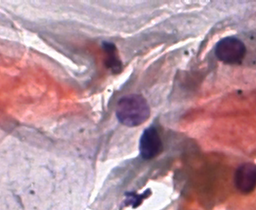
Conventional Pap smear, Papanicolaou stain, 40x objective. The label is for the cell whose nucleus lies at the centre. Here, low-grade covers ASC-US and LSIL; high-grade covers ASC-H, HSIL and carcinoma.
Grade: negative for intraepithelial lesion or malignancy (NILM)